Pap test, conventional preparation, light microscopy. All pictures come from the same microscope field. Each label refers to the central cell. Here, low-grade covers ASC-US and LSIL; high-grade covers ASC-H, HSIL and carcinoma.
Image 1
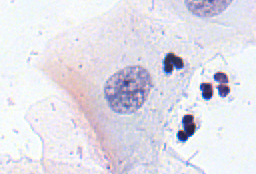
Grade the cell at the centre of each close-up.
Read as negative for intraepithelial lesion or malignancy (NILM).
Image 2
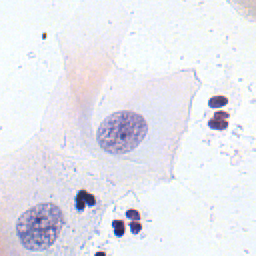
Interpretation: negative for intraepithelial lesion or malignancy (NILM).
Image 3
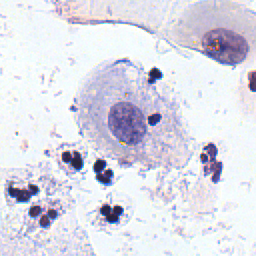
Interpretation: negative for intraepithelial lesion or malignancy (NILM).
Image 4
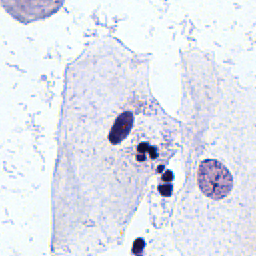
Read as negative for intraepithelial lesion or malignancy (NILM).